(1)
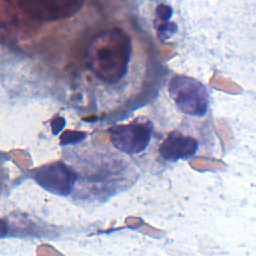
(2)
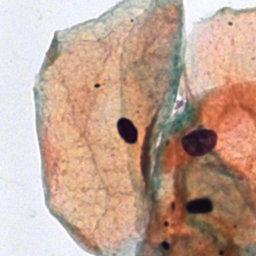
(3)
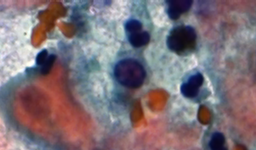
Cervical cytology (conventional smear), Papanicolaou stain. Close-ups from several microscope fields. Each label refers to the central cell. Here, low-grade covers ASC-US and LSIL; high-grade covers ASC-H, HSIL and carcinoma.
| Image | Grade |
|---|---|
| 1 | negative for intraepithelial lesion or malignancy (NILM) |
| 2 | negative for intraepithelial lesion or malignancy (NILM) |
| 3 | negative for intraepithelial lesion or malignancy (NILM) |